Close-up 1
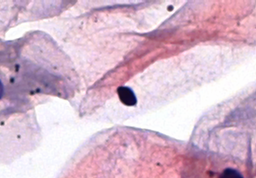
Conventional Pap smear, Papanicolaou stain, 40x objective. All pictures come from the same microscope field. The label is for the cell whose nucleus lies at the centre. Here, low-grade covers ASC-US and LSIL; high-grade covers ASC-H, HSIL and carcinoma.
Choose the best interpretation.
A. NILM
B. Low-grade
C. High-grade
A. NILM
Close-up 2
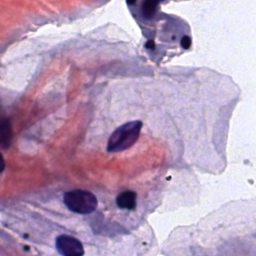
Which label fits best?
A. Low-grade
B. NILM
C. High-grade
B. NILM
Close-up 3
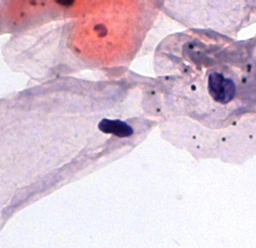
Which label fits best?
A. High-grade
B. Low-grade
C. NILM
C. NILM